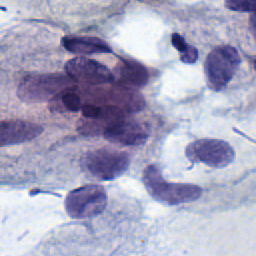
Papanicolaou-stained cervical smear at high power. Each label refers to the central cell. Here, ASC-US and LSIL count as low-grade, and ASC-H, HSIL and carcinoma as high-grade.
{"grade": "NILM"}